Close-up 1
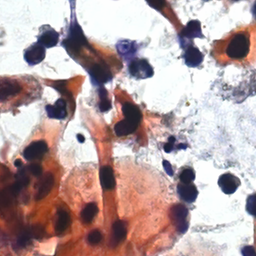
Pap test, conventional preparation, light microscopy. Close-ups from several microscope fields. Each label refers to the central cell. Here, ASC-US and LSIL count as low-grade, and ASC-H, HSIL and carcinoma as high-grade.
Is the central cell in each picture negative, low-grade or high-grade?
High-grade squamous abnormality (ASC-H, HSIL or carcinoma).
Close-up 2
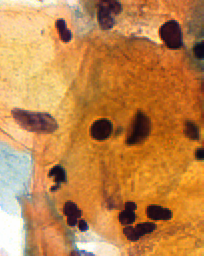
Seen here: NILM.
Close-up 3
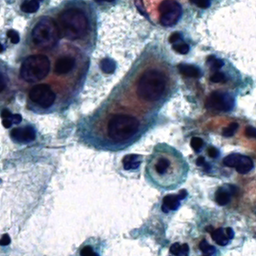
Classified as high-grade squamous abnormality (ASC-H, HSIL or carcinoma).
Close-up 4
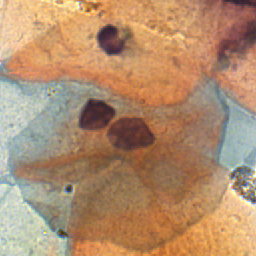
Classified as NILM.
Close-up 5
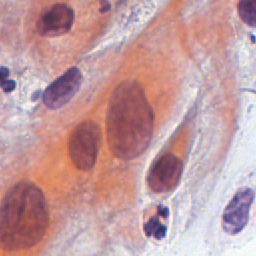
Interpretation: low-grade (ASC-US or LSIL).